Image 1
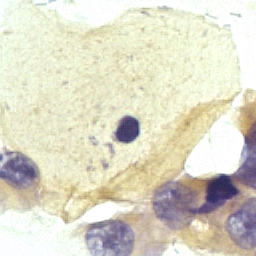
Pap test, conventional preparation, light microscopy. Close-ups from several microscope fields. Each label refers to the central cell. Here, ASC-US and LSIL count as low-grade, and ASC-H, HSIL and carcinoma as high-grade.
Grade: NILM
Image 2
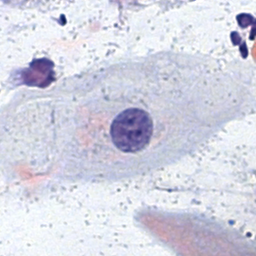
Grade: NILM
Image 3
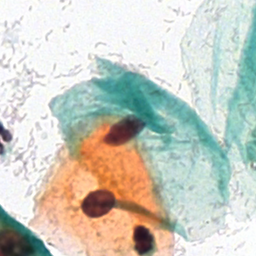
Grade: NILM